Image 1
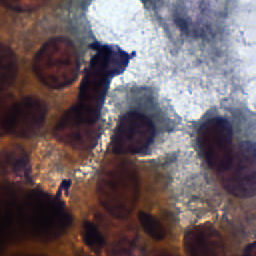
Papanicolaou-stained cervical smear at high power.
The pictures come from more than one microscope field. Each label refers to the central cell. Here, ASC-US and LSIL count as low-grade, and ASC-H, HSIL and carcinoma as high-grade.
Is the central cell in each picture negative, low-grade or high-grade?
Seen here: high-grade squamous abnormality (ASC-H, HSIL or carcinoma).
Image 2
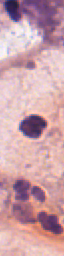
Seen here: negative for intraepithelial lesion or malignancy (NILM).
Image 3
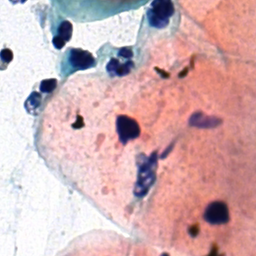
Read as negative for intraepithelial lesion or malignancy (NILM).
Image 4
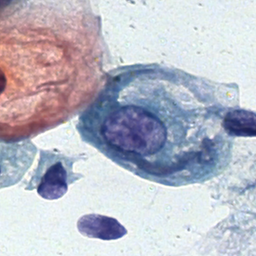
Low-grade.
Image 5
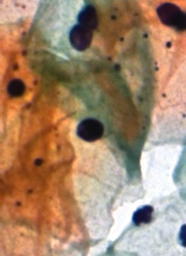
Classified as negative for intraepithelial lesion or malignancy (NILM).